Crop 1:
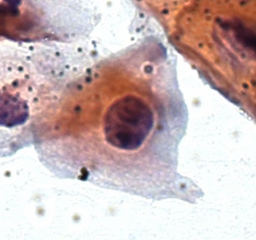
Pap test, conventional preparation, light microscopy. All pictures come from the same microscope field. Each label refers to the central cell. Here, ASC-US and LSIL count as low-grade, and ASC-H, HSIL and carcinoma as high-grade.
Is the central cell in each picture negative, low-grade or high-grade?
Interpretation: low-grade range, ASC-US to LSIL.
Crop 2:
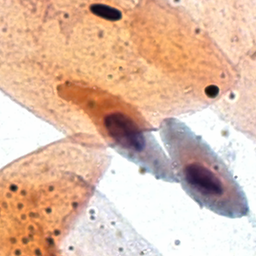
Interpretation: NILM.
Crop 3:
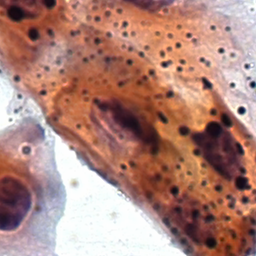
Seen here: low-grade range, ASC-US to LSIL.
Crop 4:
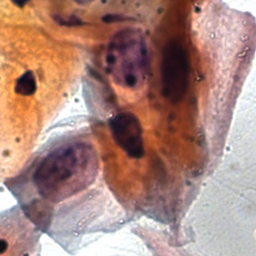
Low-grade range, ASC-US to LSIL.
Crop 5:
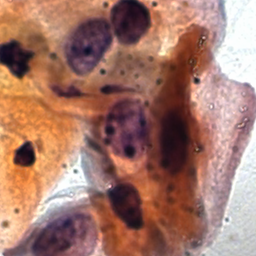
Classified as low-grade range, ASC-US to LSIL.
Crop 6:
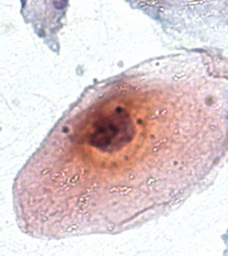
Interpretation: low-grade range, ASC-US to LSIL.